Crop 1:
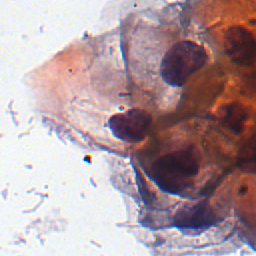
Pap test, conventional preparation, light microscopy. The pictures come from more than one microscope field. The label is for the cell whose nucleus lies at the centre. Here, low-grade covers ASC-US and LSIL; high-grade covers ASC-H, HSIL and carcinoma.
Interpretation: low-grade range, ASC-US to LSIL.
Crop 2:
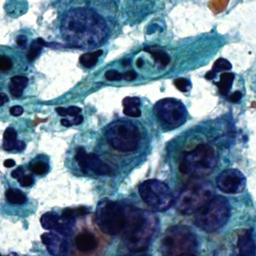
Classified as high-grade.
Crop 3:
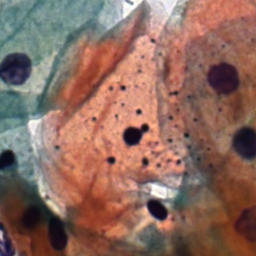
Classified as NILM.
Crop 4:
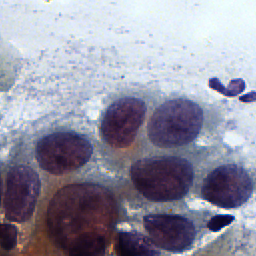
Classified as high-grade.
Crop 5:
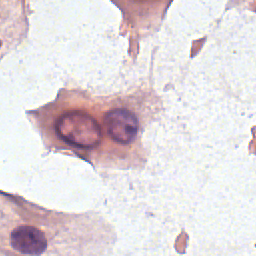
Read as NILM.